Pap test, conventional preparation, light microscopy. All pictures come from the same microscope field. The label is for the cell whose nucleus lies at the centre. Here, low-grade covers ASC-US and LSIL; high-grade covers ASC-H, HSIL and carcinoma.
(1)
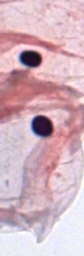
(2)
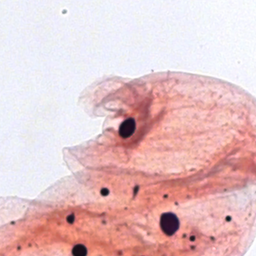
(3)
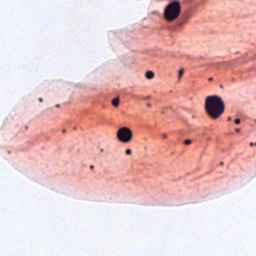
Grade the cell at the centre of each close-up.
Image 1: NILM
Image 2: NILM
Image 3: NILM